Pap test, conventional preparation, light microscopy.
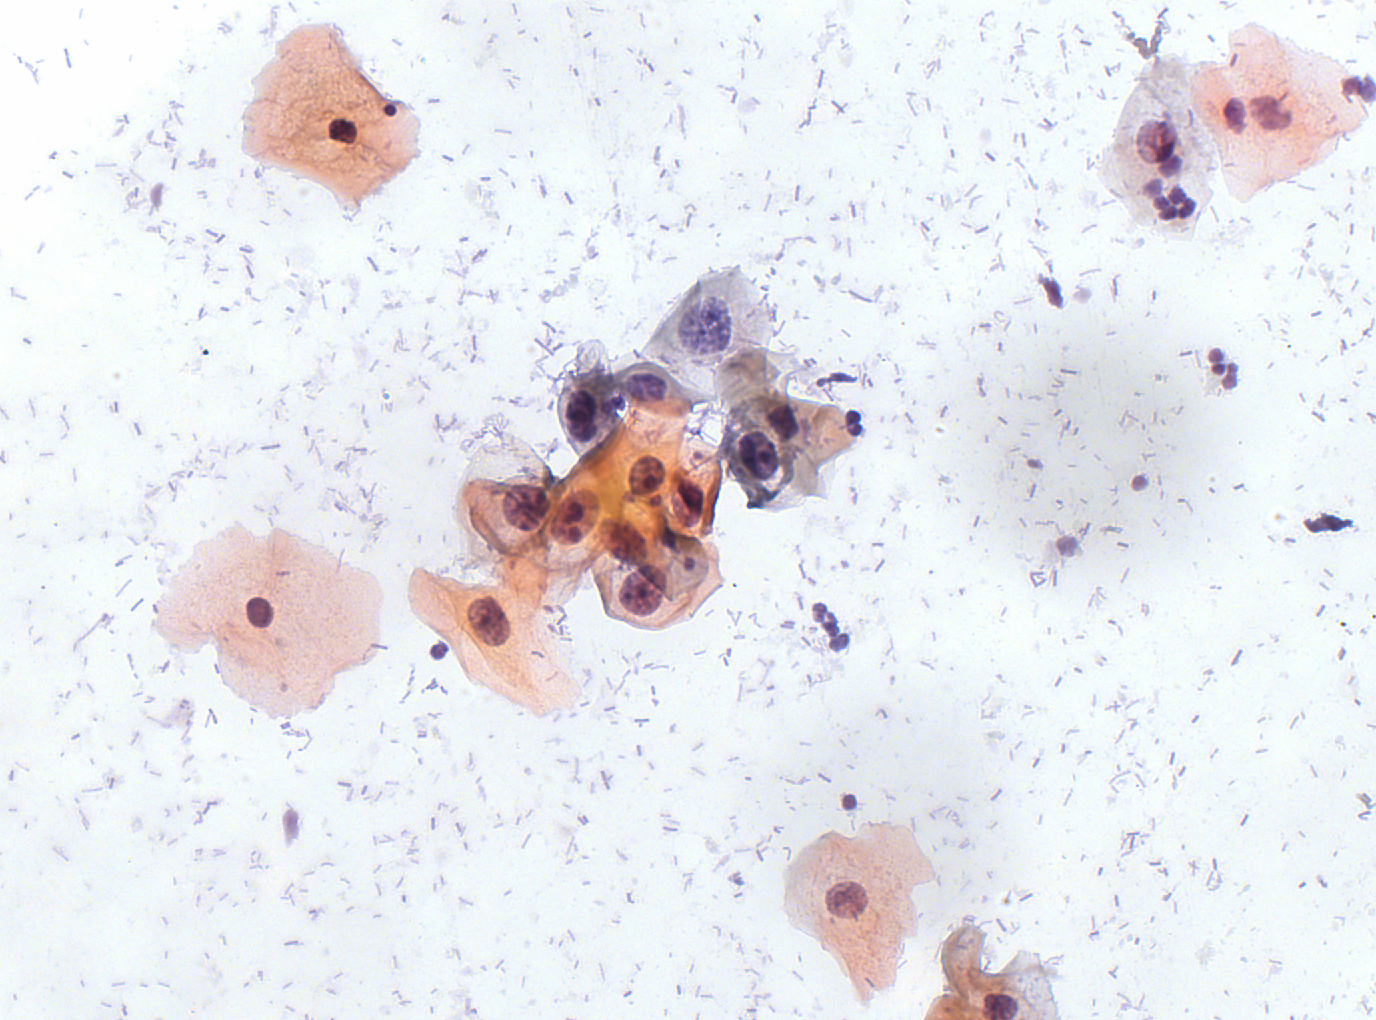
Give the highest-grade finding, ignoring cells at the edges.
Low-grade (ASC-US or LSIL).
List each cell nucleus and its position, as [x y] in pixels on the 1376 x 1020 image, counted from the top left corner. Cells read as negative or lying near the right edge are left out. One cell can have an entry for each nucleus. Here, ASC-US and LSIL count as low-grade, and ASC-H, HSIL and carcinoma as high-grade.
Low-grade at [703 333]
Low-grade at [648 389]
Low-grade at [585 402]
Low-grade at [783 424]
Low-grade at [583 427]
Low-grade at [763 455]
Low-grade at [648 472]
Low-grade at [692 501]
Low-grade at [527 504]
Low-grade at [589 514]
Low-grade at [627 542]
Low-grade at [647 590]
Low-grade at [493 621]